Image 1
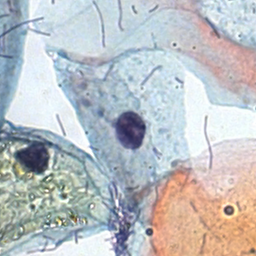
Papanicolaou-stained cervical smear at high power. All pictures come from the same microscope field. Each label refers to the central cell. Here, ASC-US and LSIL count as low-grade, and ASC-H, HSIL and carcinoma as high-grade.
{"grade": "NILM"}
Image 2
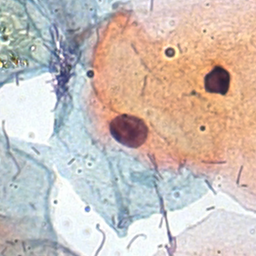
{"grade": "NILM"}
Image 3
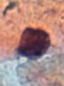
{"grade": "NILM"}
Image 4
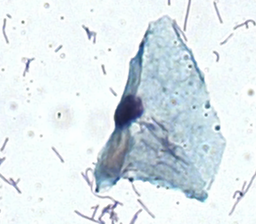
{"grade": "NILM"}
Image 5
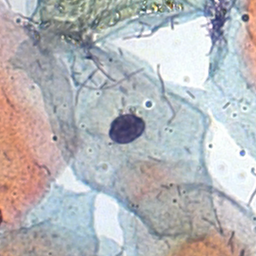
{"grade": "NILM"}